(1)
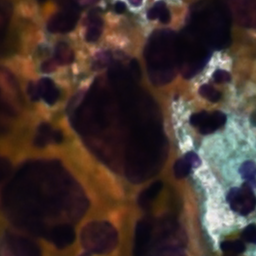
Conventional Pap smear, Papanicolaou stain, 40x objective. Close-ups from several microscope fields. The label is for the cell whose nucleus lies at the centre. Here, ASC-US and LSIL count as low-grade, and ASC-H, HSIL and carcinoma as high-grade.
Grade: high-grade (ASC-H or worse)
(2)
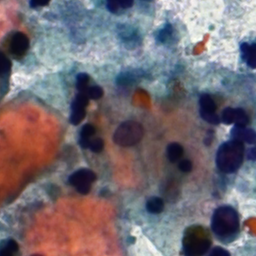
Grade: negative for intraepithelial lesion or malignancy (NILM)
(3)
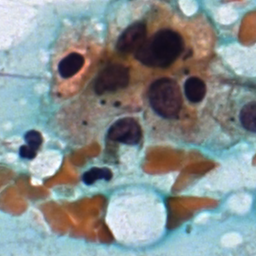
Grade: high-grade (ASC-H or worse)
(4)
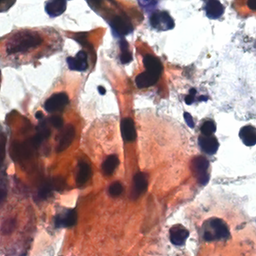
Grade: high-grade (ASC-H or worse)